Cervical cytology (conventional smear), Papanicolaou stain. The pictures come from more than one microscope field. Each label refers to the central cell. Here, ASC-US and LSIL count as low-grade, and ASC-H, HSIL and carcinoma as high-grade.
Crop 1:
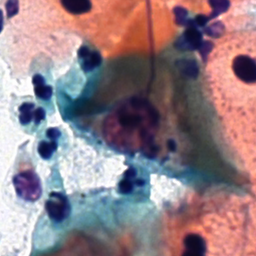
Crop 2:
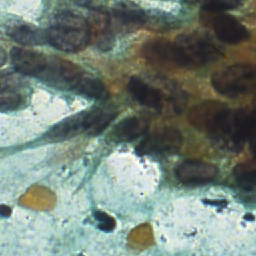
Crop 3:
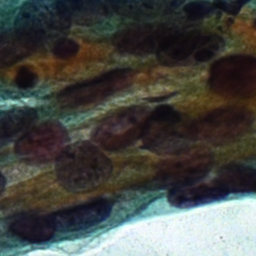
Crop 1: atypical or low-grade squamous change (ASC-US or LSIL)
Crop 2: high-grade (ASC-H or worse)
Crop 3: high-grade (ASC-H or worse)